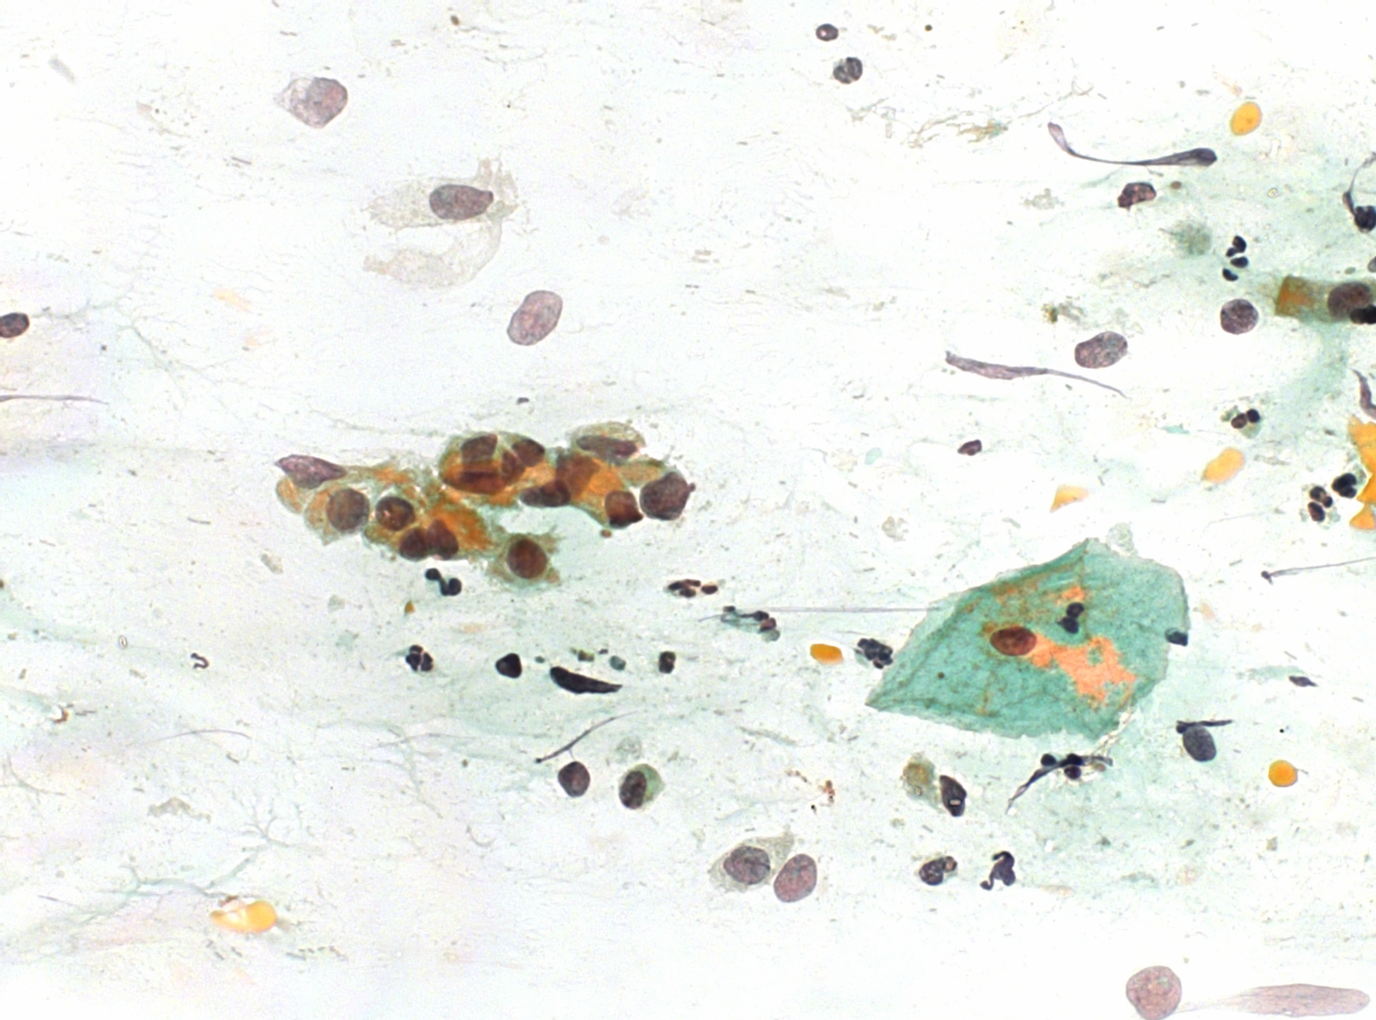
Papanicolaou-stained cervical smear at high power.
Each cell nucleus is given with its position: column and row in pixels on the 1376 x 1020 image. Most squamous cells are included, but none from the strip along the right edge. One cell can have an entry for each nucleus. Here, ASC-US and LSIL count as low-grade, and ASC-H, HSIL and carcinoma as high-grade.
- column 475, row 444: high-grade
- column 610, row 447: high-grade
- column 529, row 452: high-grade
- column 309, row 468: high-grade
- column 514, row 468: high-grade
- column 573, row 469: high-grade
- column 484, row 482: high-grade
- column 547, row 492: high-grade
- column 662, row 495: high-grade
- column 619, row 505: high-grade
- column 344, row 512: high-grade
- column 394, row 512: high-grade
- column 419, row 537: high-grade
- column 442, row 540: high-grade
- column 528, row 555: high-grade
- column 1014, row 645: NILM
Most severe finding listed: high-grade (ASC-H or worse).